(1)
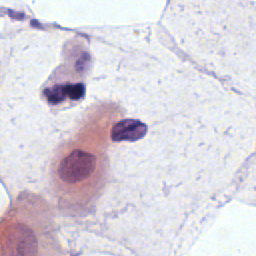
Papanicolaou-stained cervical smear at high power.
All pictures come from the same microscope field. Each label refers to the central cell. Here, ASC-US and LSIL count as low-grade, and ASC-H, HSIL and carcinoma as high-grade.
Grade: NILM
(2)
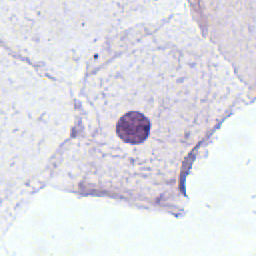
Grade: NILM
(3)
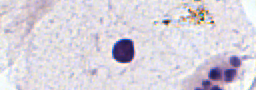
Grade: NILM
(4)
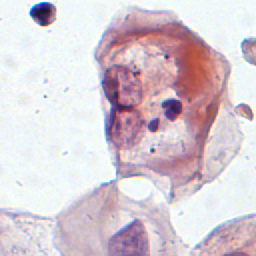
Grade: low-grade range, ASC-US to LSIL
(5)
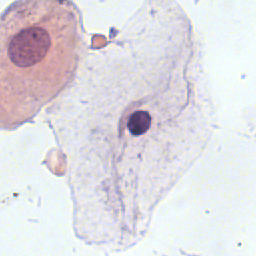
Grade: NILM
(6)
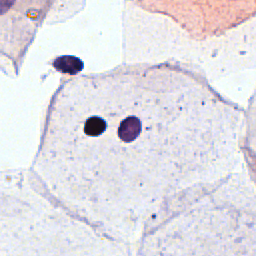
Grade: NILM
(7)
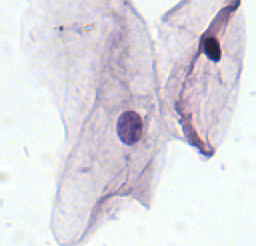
Grade: NILM
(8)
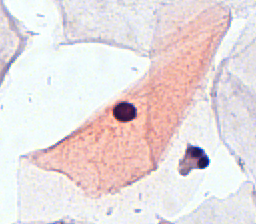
Grade: NILM